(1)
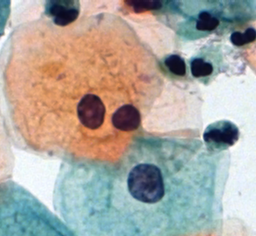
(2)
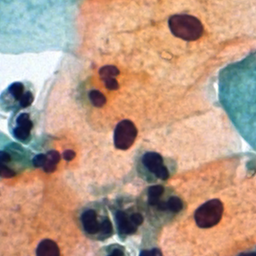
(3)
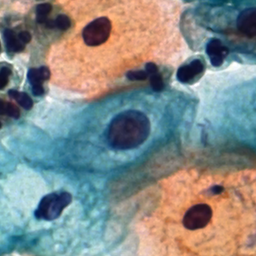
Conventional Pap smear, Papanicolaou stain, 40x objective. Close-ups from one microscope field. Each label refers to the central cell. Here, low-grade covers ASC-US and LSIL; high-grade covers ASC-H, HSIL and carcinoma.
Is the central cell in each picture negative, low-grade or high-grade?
Image 1: negative for intraepithelial lesion or malignancy (NILM)
Image 2: negative for intraepithelial lesion or malignancy (NILM)
Image 3: negative for intraepithelial lesion or malignancy (NILM)